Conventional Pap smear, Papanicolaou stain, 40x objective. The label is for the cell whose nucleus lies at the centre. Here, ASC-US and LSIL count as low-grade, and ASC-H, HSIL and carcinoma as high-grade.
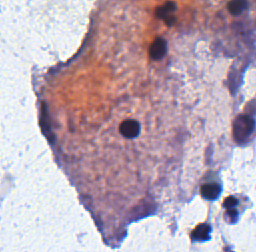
Negative for intraepithelial lesion or malignancy (NILM).